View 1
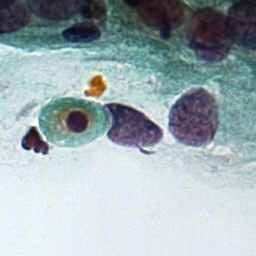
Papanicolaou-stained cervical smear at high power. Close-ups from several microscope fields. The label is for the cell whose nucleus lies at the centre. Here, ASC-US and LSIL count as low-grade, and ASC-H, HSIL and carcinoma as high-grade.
High-grade (ASC-H or worse).
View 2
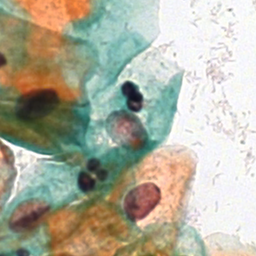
Classified as negative for intraepithelial lesion or malignancy (NILM).
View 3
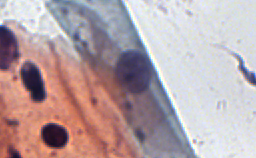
Classified as negative for intraepithelial lesion or malignancy (NILM).